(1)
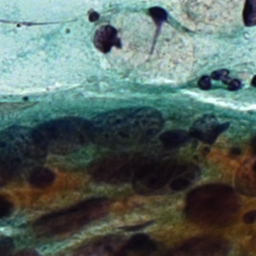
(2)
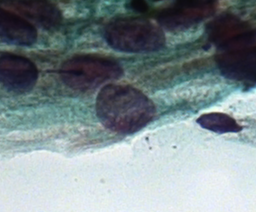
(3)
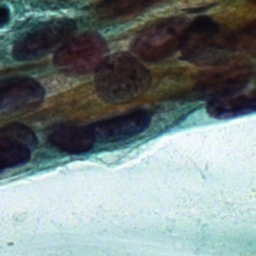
Conventional Pap smear, Papanicolaou stain, 40x objective.
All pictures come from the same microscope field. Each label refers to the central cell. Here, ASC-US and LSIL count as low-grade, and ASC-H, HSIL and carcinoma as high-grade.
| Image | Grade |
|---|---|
| 1 | high-grade |
| 2 | high-grade |
| 3 | high-grade |